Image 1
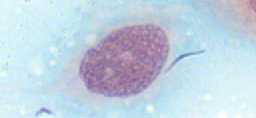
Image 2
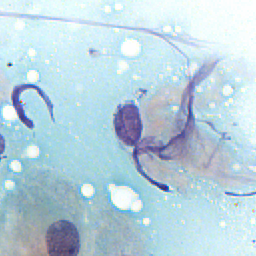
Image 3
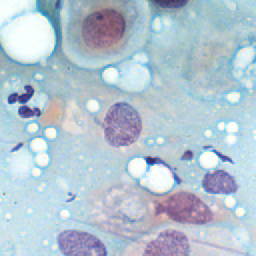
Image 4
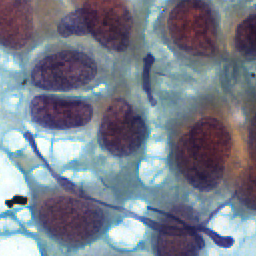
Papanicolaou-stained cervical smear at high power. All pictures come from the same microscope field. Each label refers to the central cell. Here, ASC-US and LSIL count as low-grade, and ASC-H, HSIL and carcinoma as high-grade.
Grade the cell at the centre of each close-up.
Image 1: high-grade squamous abnormality (ASC-H, HSIL or carcinoma)
Image 2: NILM
Image 3: NILM
Image 4: high-grade squamous abnormality (ASC-H, HSIL or carcinoma)